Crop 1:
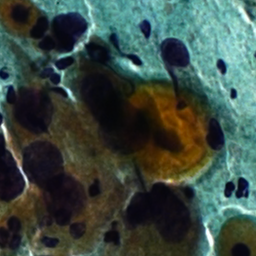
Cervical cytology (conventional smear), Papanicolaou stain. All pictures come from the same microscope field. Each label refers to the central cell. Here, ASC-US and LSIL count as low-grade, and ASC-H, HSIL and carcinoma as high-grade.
Seen here: high-grade range, ASC-H to squamous cell carcinoma.
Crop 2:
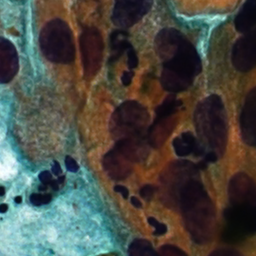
Read as high-grade range, ASC-H to squamous cell carcinoma.
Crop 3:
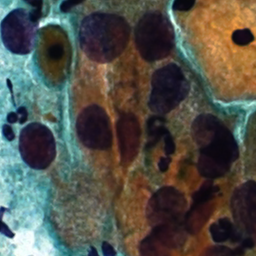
Read as high-grade range, ASC-H to squamous cell carcinoma.
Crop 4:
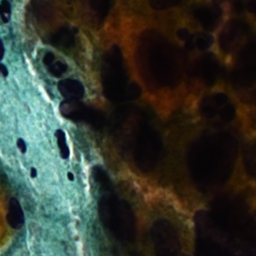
High-grade range, ASC-H to squamous cell carcinoma.